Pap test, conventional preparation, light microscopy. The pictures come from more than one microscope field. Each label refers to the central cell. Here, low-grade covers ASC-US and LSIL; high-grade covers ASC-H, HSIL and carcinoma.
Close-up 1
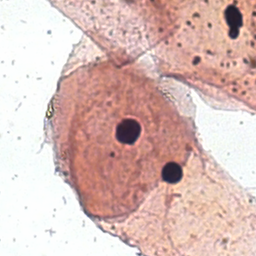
Grade: negative (NILM)
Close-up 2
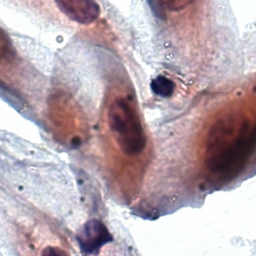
Grade: atypical or low-grade squamous change (ASC-US or LSIL)
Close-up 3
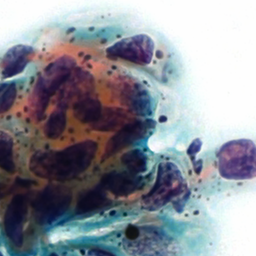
Grade: high-grade (ASC-H or worse)
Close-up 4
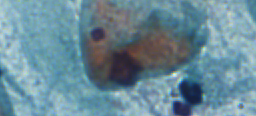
Grade: negative (NILM)